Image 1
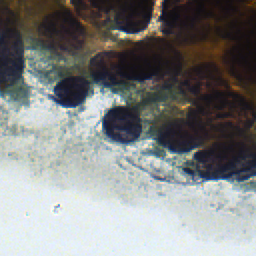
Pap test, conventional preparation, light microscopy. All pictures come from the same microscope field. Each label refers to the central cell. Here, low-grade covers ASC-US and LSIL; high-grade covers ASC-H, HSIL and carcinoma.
Grade: high-grade squamous abnormality (ASC-H, HSIL or carcinoma)
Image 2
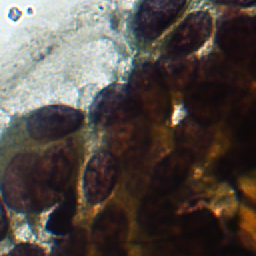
Grade: high-grade squamous abnormality (ASC-H, HSIL or carcinoma)
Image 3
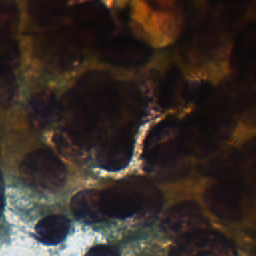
Grade: high-grade squamous abnormality (ASC-H, HSIL or carcinoma)